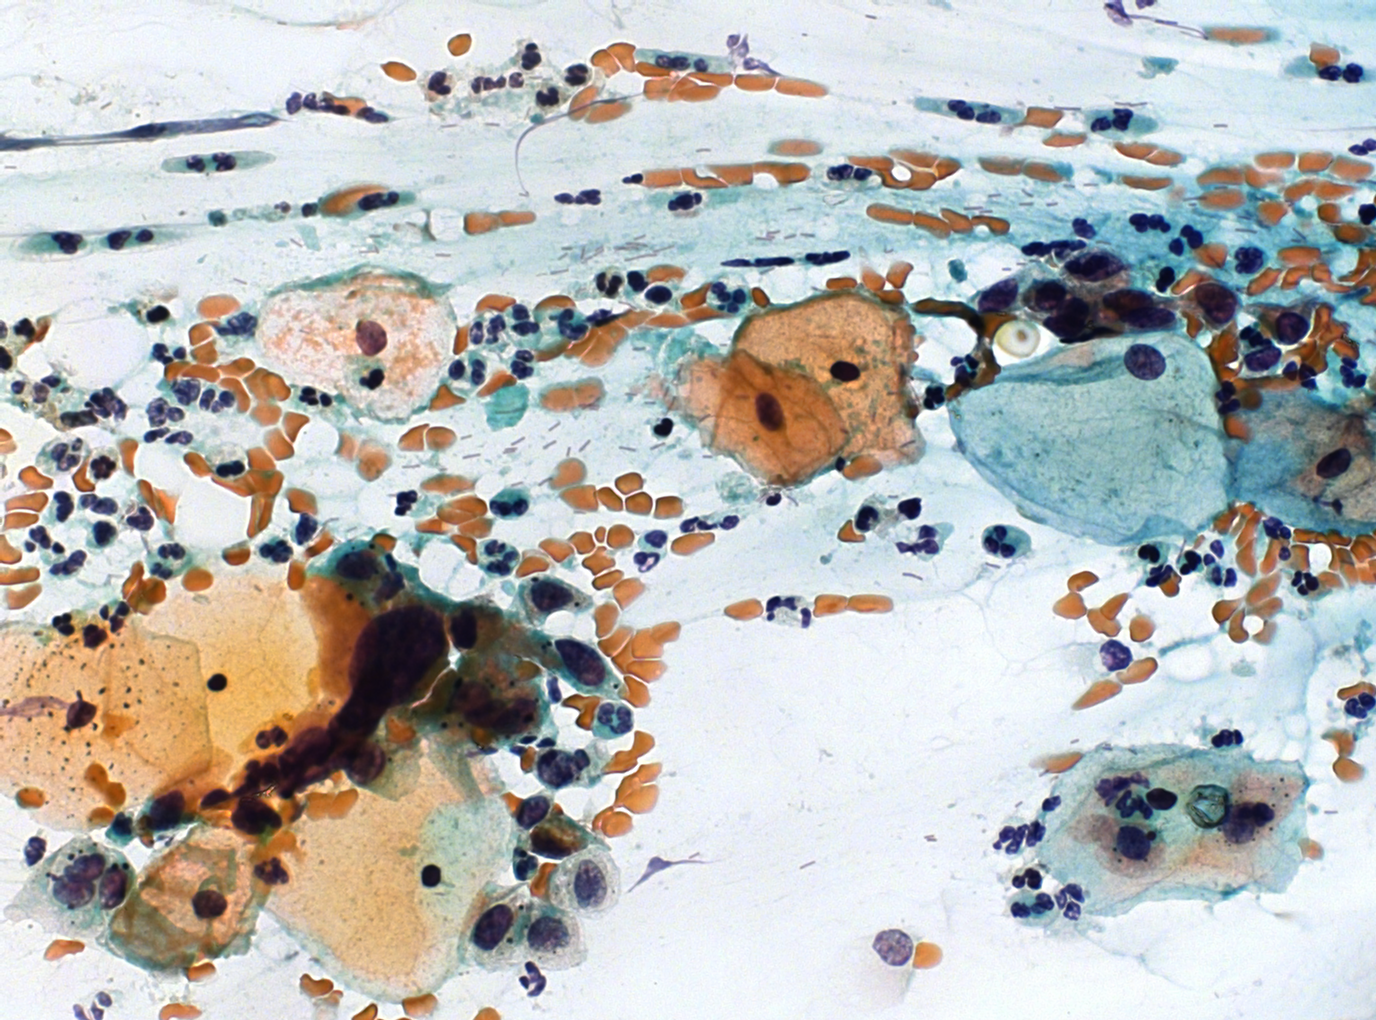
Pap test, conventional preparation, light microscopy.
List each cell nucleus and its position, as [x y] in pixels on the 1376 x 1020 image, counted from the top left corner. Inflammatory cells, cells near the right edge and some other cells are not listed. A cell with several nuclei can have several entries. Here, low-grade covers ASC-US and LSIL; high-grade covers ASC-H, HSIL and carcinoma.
High-grade (ASC-H or worse): [1097 266]; [1000 294]; [1050 295]; [1138 297]; [1218 300]; [1154 314]; [1064 317]; [353 567]; [545 594]; [469 629]; [578 655]; [405 660]; [467 696]; [492 715]; [519 717]; [309 744]; [562 760]; [367 766]; [168 802]; [537 804]; [259 817]; [94 864]; [590 874]; [80 881]; [117 882]; [494 921]; [549 927]
Negative (NILM): [368 333]; [1143 363]; [850 365]; [772 407]; [218 674]; [85 715]; [1240 825]; [1130 839]; [435 873]; [203 901]; [902 943]
Listed nuclei by grade: 27 high-grade and 11 NILM.
Highest grade among these cells: high-grade squamous abnormality (ASC-H, HSIL or carcinoma).